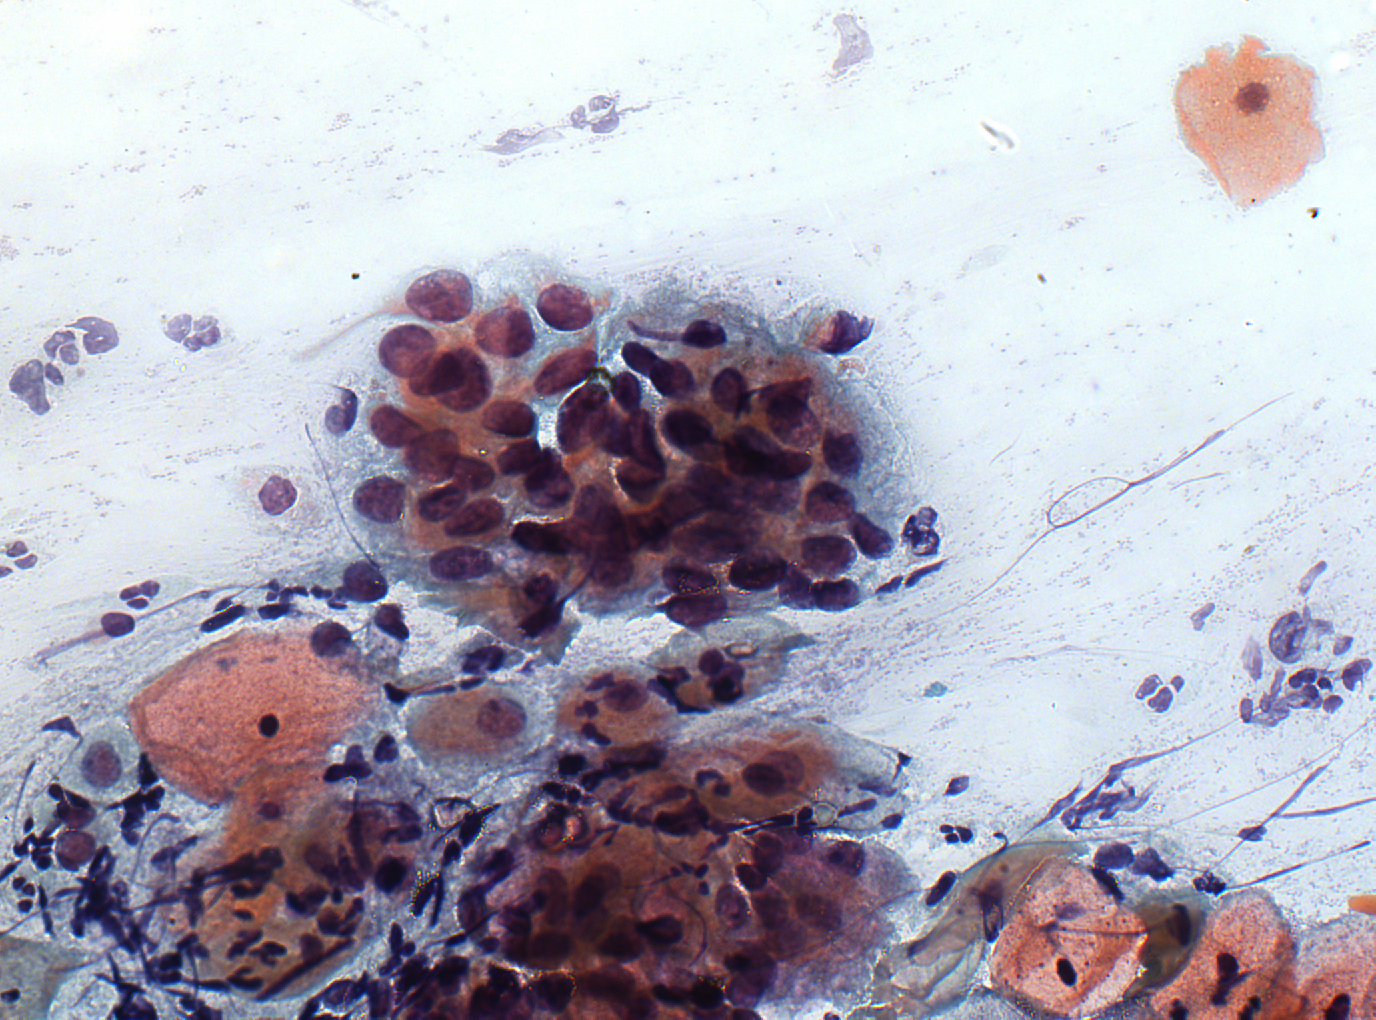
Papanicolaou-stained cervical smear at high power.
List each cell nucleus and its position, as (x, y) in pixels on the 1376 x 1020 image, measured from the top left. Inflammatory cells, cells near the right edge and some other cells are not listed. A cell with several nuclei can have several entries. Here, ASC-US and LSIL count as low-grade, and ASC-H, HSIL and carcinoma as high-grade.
High-grade range, ASC-H to squamous cell carcinoma: (437, 291); (573, 301); (512, 323); (845, 328); (704, 331); (408, 348); (643, 363); (432, 365); (677, 369); (567, 373); (472, 383); (634, 383); (730, 390); (789, 396); (583, 413); (390, 414); (513, 416); (794, 418); (698, 441); (434, 454); (752, 454); (845, 455); (524, 456); (787, 464); (468, 469); (545, 469); (724, 483); (555, 489); (387, 495); (448, 496); (830, 500); (688, 503); (589, 504); (472, 509); (742, 516); (610, 533); (538, 535); (879, 536); (710, 540); (834, 553); (462, 559); (615, 565); (765, 566); (698, 578); (807, 585); (837, 588); (534, 604); (704, 616)
Negative for intraepithelial lesion or malignancy (NILM): (1248, 94); (717, 654); (625, 697); (505, 715); (269, 726); (790, 762); (90, 767); (764, 772); (694, 814); (375, 821); (795, 836); (73, 840); (848, 849); (770, 859); (312, 860); (760, 865); (345, 874); (588, 875); (553, 880); (309, 881); (994, 895); (734, 901); (520, 915); (819, 915); (1177, 920); (603, 921); (652, 932); (633, 934); (787, 934); (518, 945); (312, 946); (547, 956); (1229, 962); (1063, 967); (759, 976); (550, 984)
Most severe finding listed: high-grade squamous abnormality (ASC-H, HSIL or carcinoma).